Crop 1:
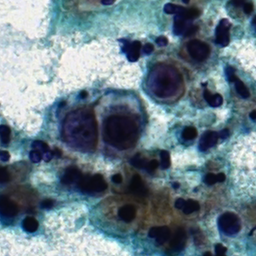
Cervical cytology (conventional smear), Papanicolaou stain.
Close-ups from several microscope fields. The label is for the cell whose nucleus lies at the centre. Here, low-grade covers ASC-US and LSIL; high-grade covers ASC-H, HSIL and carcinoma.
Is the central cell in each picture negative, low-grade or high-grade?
Seen here: high-grade squamous abnormality (ASC-H, HSIL or carcinoma).
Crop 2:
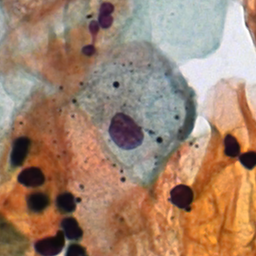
Seen here: negative (NILM).
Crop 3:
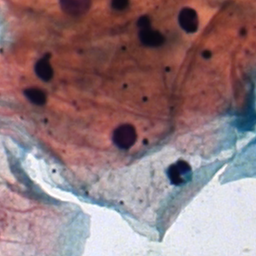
Read as negative (NILM).
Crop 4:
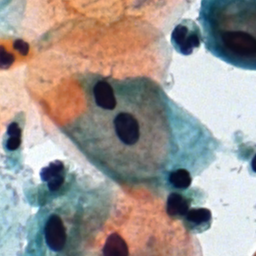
Seen here: negative (NILM).
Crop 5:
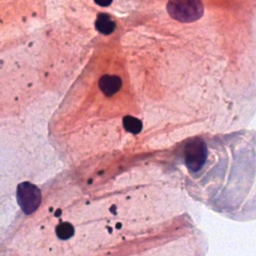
Classified as negative (NILM).